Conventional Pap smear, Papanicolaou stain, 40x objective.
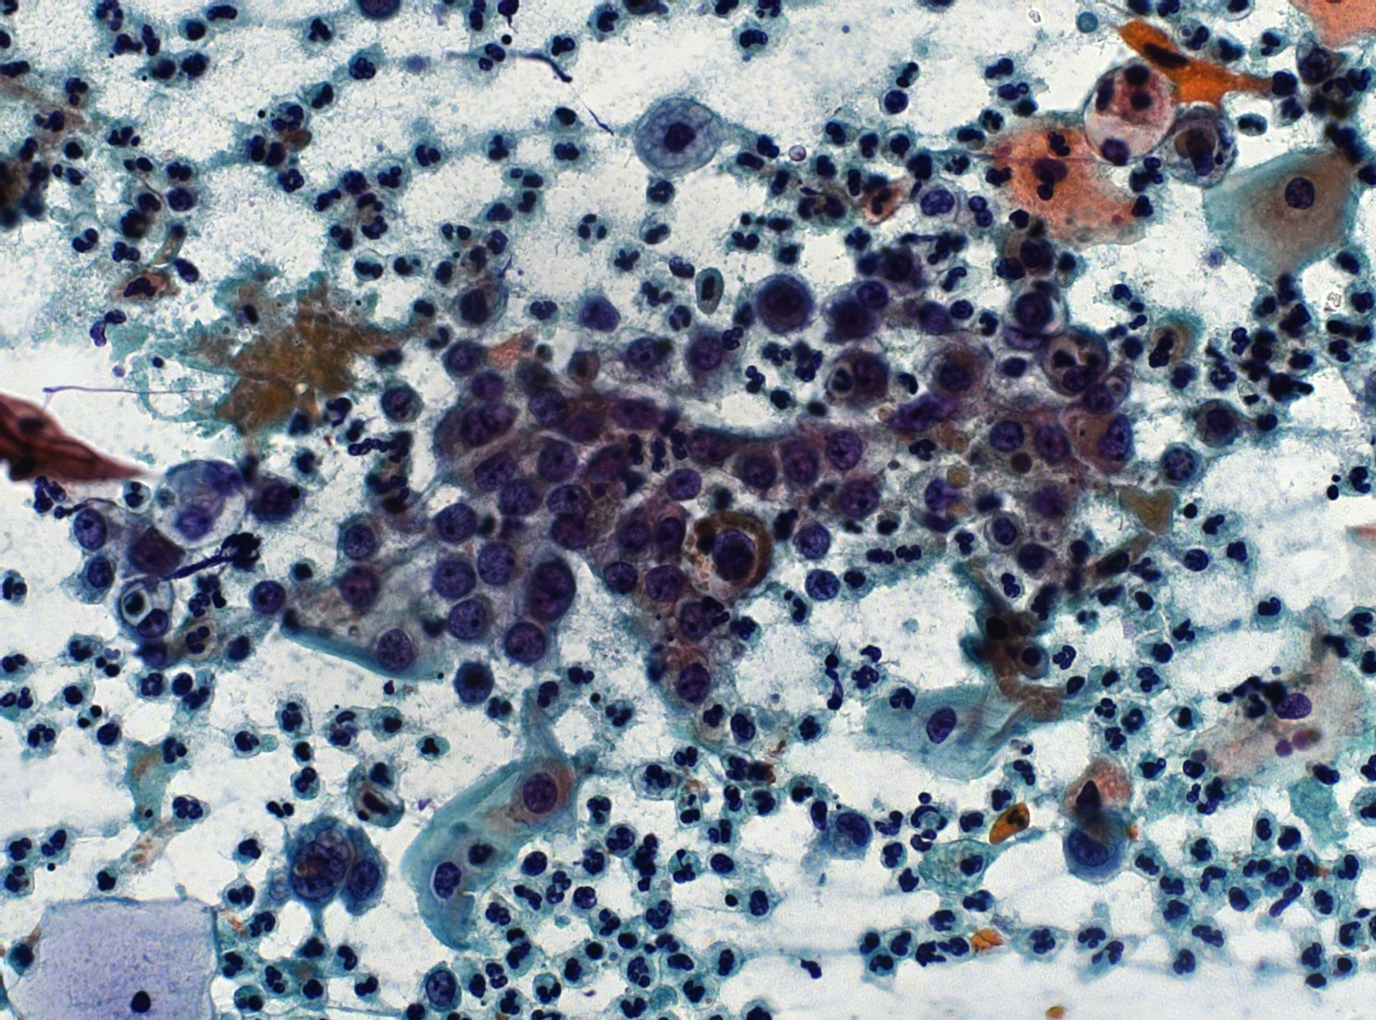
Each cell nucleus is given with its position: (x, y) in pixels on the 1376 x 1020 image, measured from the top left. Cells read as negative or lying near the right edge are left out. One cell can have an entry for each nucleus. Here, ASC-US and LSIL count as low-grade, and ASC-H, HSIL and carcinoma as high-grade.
High-grade at (1167, 57)
Low-grade at (680, 139)
High-grade at (1201, 143)
Low-grade at (1053, 169)
High-grade at (782, 298)
High-grade at (473, 302)
High-grade at (600, 312)
High-grade at (932, 313)
High-grade at (855, 316)
High-grade at (1024, 338)
High-grade at (714, 349)
High-grade at (466, 355)
High-grade at (648, 355)
High-grade at (1077, 374)
High-grade at (863, 379)
High-grade at (401, 404)
High-grade at (553, 406)
High-grade at (634, 411)
High-grade at (503, 418)
High-grade at (1223, 423)
High-grade at (472, 428)
High-grade at (583, 428)
High-grade at (1117, 438)
High-grade at (1052, 445)
High-grade at (849, 446)
High-grade at (704, 449)
High-grade at (804, 451)
High-grade at (558, 458)
High-grade at (498, 459)
High-grade at (762, 466)
High-grade at (1180, 466)
High-grade at (687, 483)
High-grade at (862, 488)
High-grade at (944, 492)
High-grade at (522, 495)
High-grade at (277, 497)
High-grade at (563, 508)
High-grade at (463, 520)
High-grade at (94, 526)
High-grade at (574, 528)
High-grade at (1007, 533)
High-grade at (355, 535)
High-grade at (814, 545)
High-grade at (158, 551)
High-grade at (737, 551)
High-grade at (1034, 552)
High-grade at (497, 561)
High-grade at (622, 573)
High-grade at (455, 576)
High-grade at (823, 582)
High-grade at (667, 583)
High-grade at (360, 585)
High-grade at (552, 588)
High-grade at (269, 594)
High-grade at (152, 611)
High-grade at (694, 618)
High-grade at (474, 623)
High-grade at (527, 636)
High-grade at (395, 650)
High-grade at (477, 681)
High-grade at (695, 684)
Low-grade at (942, 721)
Low-grade at (542, 793)
High-grade at (1089, 847)
High-grade at (322, 870)
Low-grade at (449, 878)
High-grade at (365, 881)
High-grade at (443, 985)
Highest grade among these cells: high-grade (ASC-H or worse).